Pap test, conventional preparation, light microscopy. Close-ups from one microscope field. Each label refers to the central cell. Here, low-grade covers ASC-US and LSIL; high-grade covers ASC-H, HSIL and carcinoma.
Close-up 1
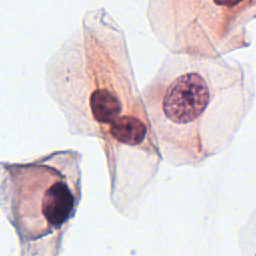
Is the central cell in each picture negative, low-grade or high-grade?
Read as atypical or low-grade squamous change (ASC-US or LSIL).
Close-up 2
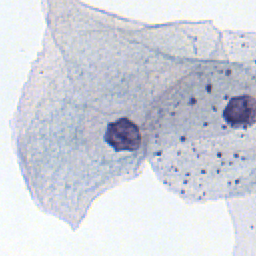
Classified as NILM.
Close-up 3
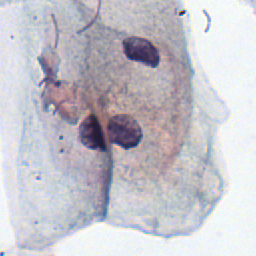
Seen here: NILM.
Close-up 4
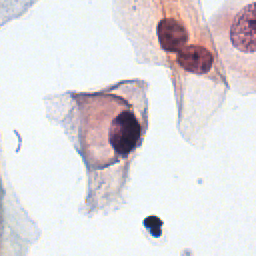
Classified as atypical or low-grade squamous change (ASC-US or LSIL).
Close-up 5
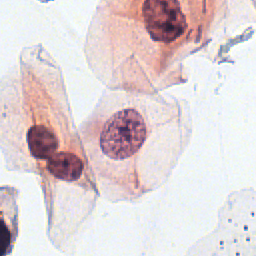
Atypical or low-grade squamous change (ASC-US or LSIL).